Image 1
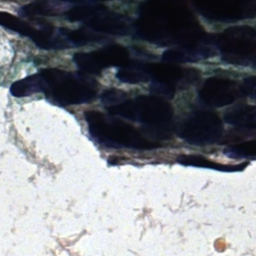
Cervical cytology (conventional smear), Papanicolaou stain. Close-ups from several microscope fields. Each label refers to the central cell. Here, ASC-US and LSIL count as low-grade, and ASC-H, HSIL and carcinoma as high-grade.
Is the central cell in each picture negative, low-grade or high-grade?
Interpretation: high-grade range, ASC-H to squamous cell carcinoma.
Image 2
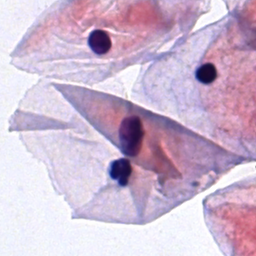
Seen here: negative (NILM).
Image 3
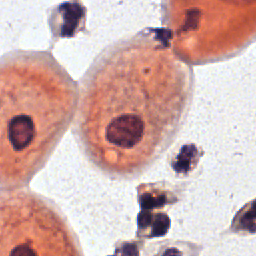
Interpretation: negative (NILM).
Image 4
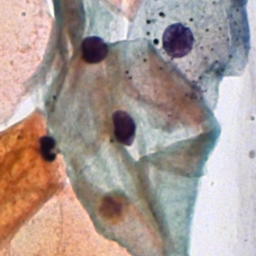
Interpretation: negative (NILM).
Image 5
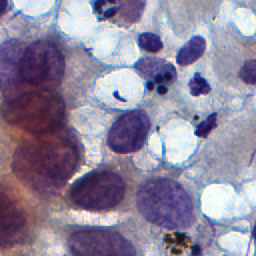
Classified as high-grade range, ASC-H to squamous cell carcinoma.
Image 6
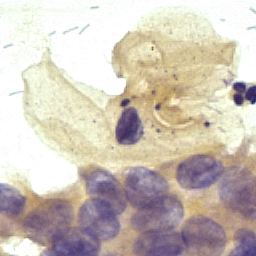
Interpretation: negative (NILM).